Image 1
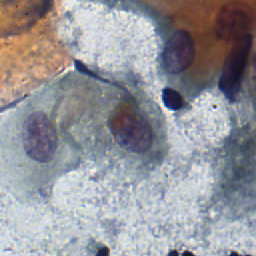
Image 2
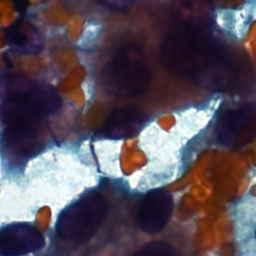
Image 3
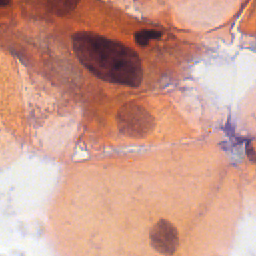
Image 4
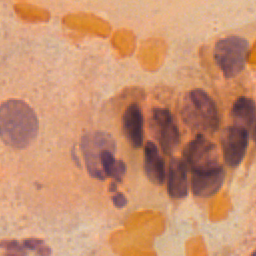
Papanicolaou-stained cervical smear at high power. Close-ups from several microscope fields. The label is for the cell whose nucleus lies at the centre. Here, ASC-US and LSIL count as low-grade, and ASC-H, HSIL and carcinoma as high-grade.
Image 1: low-grade range, ASC-US to LSIL
Image 2: high-grade (ASC-H or worse)
Image 3: negative for intraepithelial lesion or malignancy (NILM)
Image 4: negative for intraepithelial lesion or malignancy (NILM)